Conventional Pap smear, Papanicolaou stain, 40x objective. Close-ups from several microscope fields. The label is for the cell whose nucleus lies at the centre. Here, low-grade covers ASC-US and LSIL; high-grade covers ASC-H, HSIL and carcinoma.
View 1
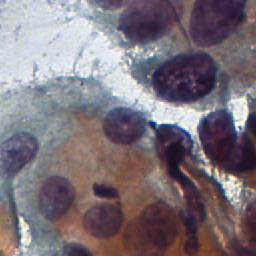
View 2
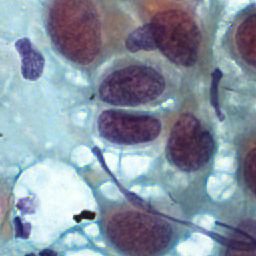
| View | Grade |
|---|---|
| 1 | atypical or low-grade squamous change (ASC-US or LSIL) |
| 2 | high-grade (ASC-H or worse) |